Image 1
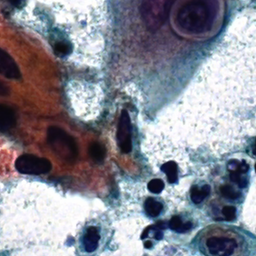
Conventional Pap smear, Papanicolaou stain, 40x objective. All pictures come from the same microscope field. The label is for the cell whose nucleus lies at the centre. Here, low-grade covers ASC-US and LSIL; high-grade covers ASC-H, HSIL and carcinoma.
Interpretation: high-grade.
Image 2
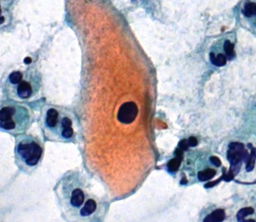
Read as low-grade range, ASC-US to LSIL.